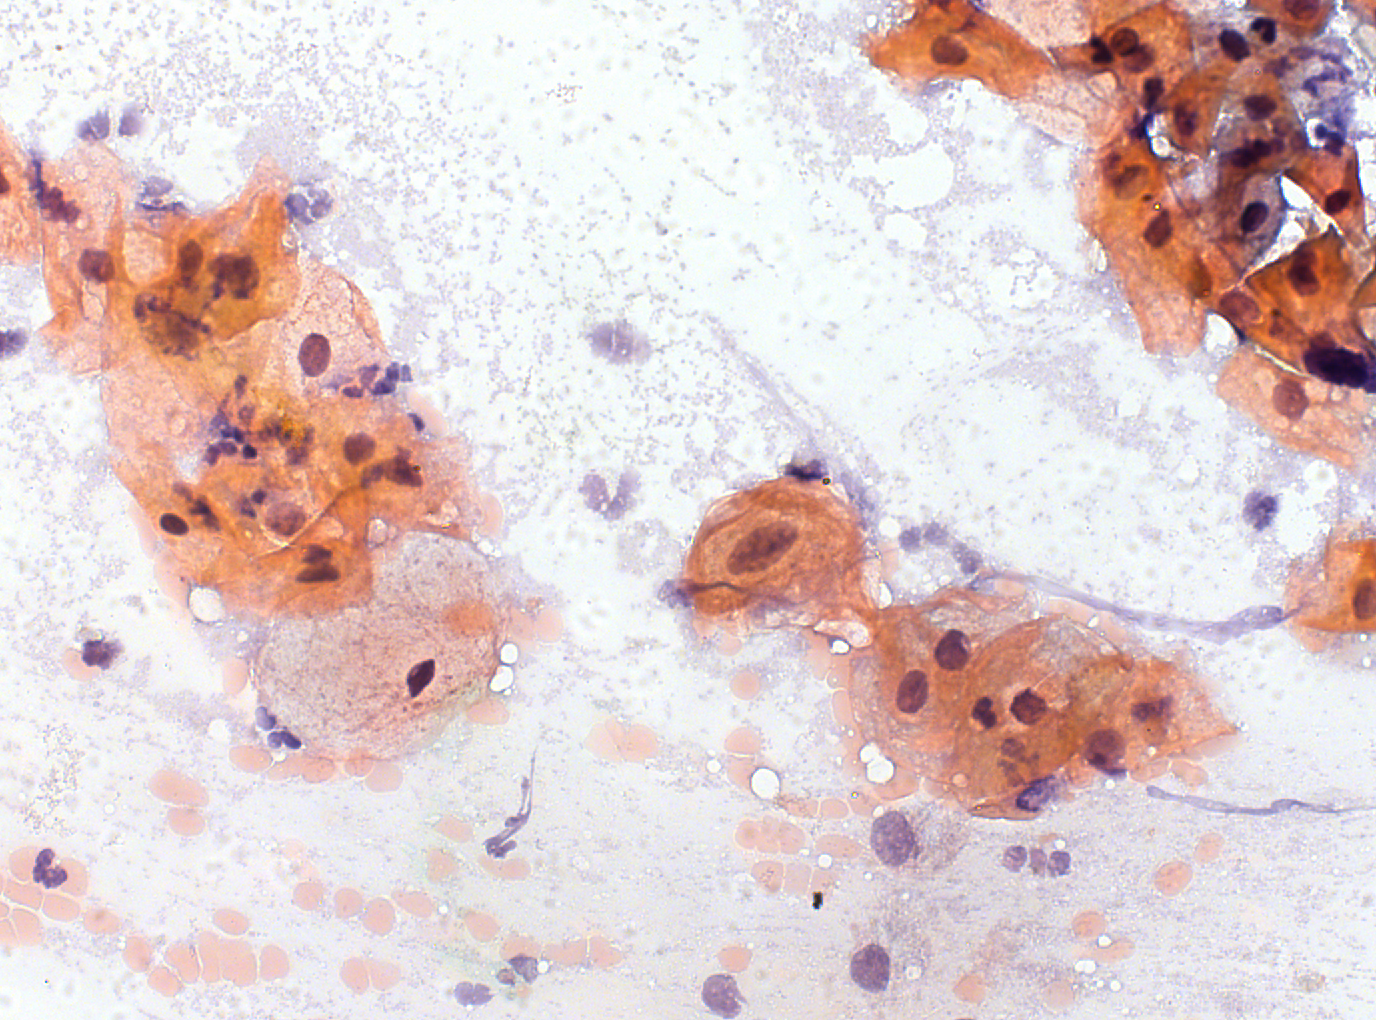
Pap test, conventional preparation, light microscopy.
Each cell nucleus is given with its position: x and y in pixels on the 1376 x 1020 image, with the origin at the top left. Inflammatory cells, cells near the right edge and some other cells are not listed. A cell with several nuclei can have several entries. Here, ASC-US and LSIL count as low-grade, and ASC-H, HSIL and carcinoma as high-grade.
Low-grade: x=767, y=547
Negative for intraepithelial lesion or malignancy (NILM): x=1232, y=43; x=1120, y=44; x=1137, y=55; x=955, y=57; x=1252, y=100; x=1187, y=110; x=1132, y=184; x=1159, y=225; x=1247, y=232; x=179, y=254; x=228, y=262; x=94, y=270; x=243, y=270; x=1197, y=284; x=1238, y=313; x=177, y=339; x=314, y=341; x=363, y=451; x=402, y=470; x=179, y=519; x=289, y=520; x=323, y=570; x=957, y=655; x=423, y=677; x=912, y=694; x=1030, y=715; x=1109, y=745; x=894, y=845; x=875, y=967
Highest grade among these cells: low-grade range, ASC-US to LSIL.